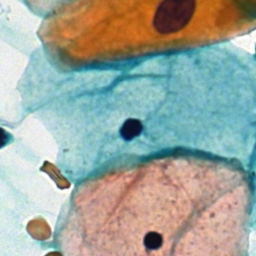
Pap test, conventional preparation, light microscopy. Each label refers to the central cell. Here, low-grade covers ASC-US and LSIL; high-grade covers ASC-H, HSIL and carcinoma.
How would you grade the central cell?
Classified as NILM.